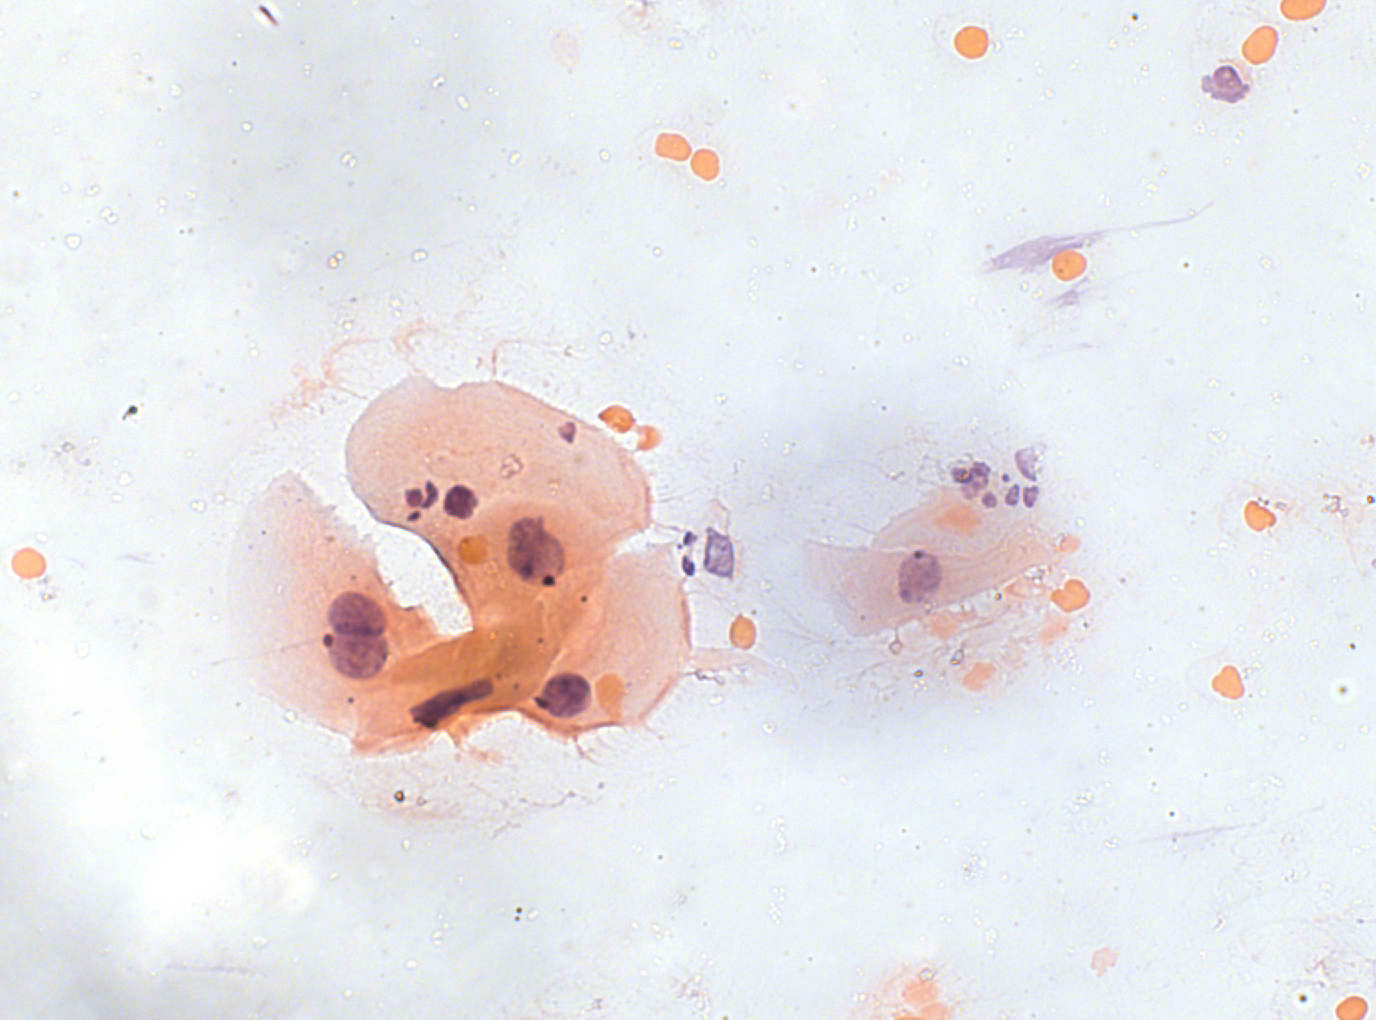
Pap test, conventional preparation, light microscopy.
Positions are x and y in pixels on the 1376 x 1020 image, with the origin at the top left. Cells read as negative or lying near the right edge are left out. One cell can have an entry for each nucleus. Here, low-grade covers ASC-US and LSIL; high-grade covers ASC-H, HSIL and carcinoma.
1. Low-grade: x=534, y=564
2. Low-grade: x=350, y=618
3. Low-grade: x=365, y=652
4. Low-grade: x=567, y=690
5. Low-grade: x=460, y=695
Most severe finding listed: low-grade (ASC-US or LSIL).